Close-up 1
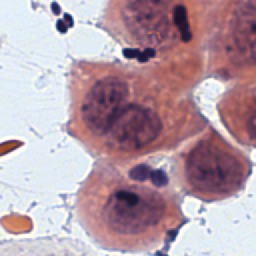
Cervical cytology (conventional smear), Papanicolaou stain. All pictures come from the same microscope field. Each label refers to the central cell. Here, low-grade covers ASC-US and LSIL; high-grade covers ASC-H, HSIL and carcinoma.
{"grade": "high-grade"}
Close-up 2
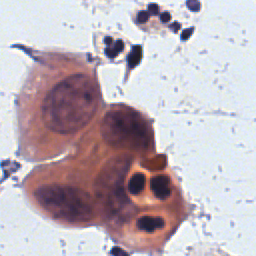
{"grade": "high-grade"}